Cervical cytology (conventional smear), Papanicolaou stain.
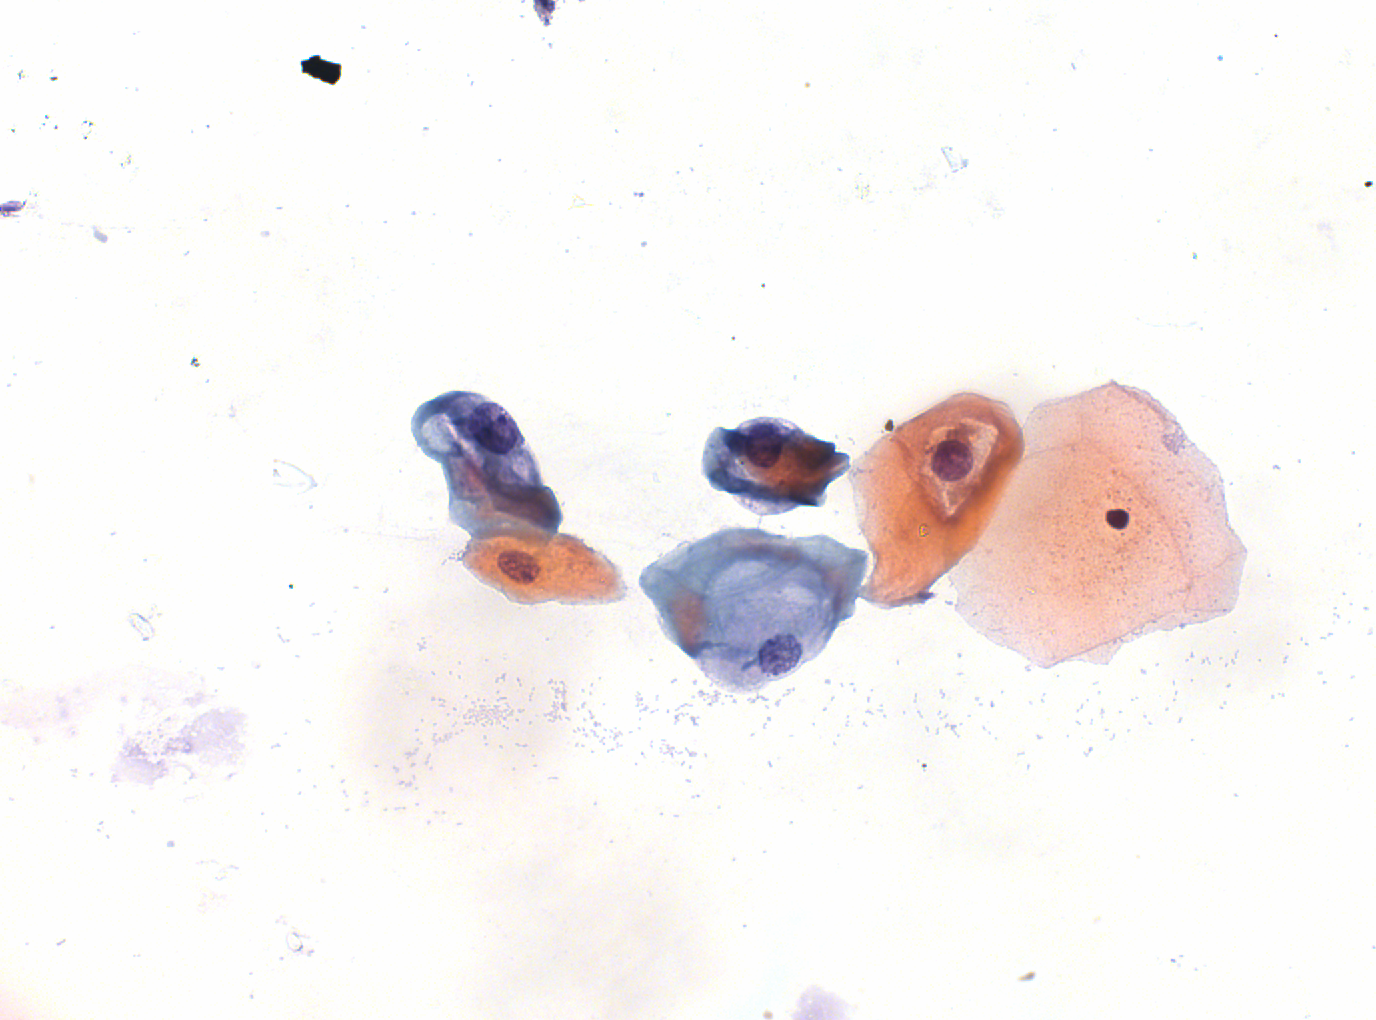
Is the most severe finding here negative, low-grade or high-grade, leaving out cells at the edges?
Low-grade (ASC-US or LSIL).
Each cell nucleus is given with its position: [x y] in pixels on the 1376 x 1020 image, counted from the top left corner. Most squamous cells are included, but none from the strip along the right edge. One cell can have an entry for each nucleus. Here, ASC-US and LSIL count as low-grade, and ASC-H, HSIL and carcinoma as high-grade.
Low-grade: [488 421]; [765 451]; [959 462]; [785 652]
Negative (NILM): [1114 512]; [519 570]